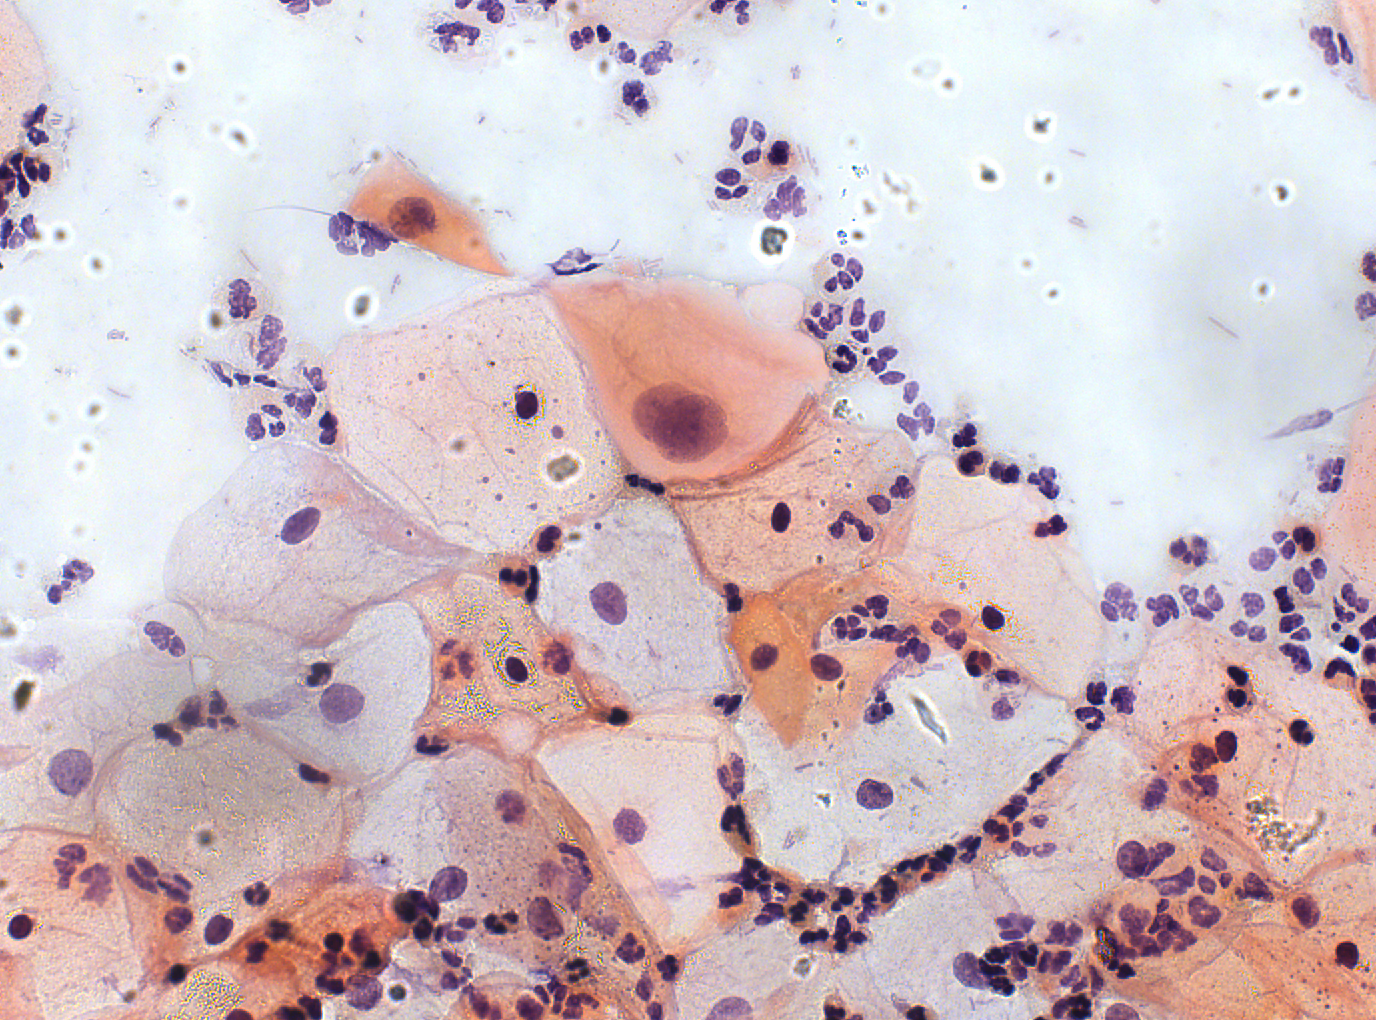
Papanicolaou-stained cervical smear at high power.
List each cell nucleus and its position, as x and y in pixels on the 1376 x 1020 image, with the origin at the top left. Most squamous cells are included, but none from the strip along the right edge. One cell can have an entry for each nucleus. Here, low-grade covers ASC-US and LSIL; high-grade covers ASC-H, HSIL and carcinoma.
1. Low-grade: x=409, y=215
2. NILM: x=523, y=403
3. Low-grade: x=663, y=412
4. Low-grade: x=690, y=427
5. NILM: x=787, y=517
6. NILM: x=307, y=523
7. NILM: x=608, y=612
8. NILM: x=1002, y=615
9. NILM: x=503, y=662
10. NILM: x=824, y=663
11. NILM: x=758, y=664
12. NILM: x=339, y=704
13. NILM: x=1223, y=747
14. NILM: x=77, y=762
15. NILM: x=873, y=792
16. NILM: x=633, y=822
17. NILM: x=1128, y=861
18. NILM: x=455, y=880
19. NILM: x=548, y=919
20. NILM: x=224, y=925
21. NILM: x=23, y=928
22. NILM: x=969, y=964
23. NILM: x=360, y=992
Listed nuclei by grade: 20 NILM and 3 low-grade.
Most severe finding listed: low-grade (ASC-US or LSIL).